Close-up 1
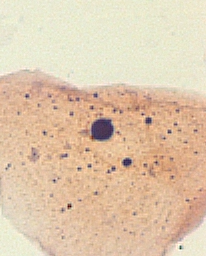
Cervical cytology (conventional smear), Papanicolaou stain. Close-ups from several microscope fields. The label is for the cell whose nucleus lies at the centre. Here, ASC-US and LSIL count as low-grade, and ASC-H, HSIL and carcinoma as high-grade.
Classified as negative for intraepithelial lesion or malignancy (NILM).
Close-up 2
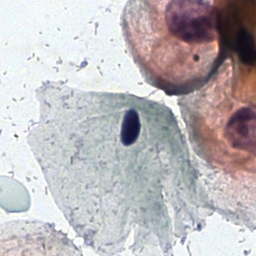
Seen here: negative for intraepithelial lesion or malignancy (NILM).
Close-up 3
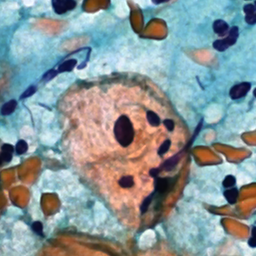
Seen here: negative for intraepithelial lesion or malignancy (NILM).
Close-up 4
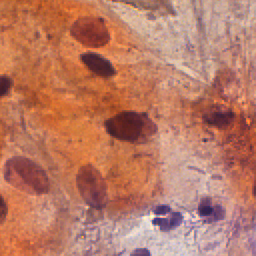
Interpretation: negative for intraepithelial lesion or malignancy (NILM).
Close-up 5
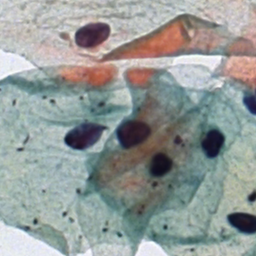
Classified as negative for intraepithelial lesion or malignancy (NILM).
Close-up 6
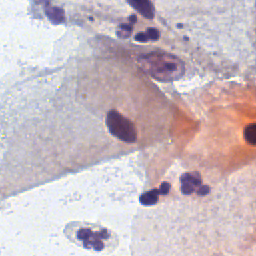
Seen here: negative for intraepithelial lesion or malignancy (NILM).
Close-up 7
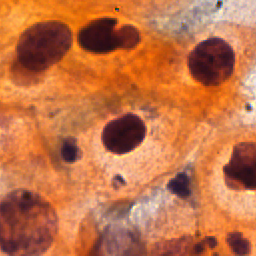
Atypical or low-grade squamous change (ASC-US or LSIL).
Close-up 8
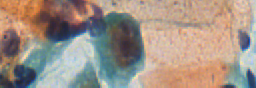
Interpretation: high-grade range, ASC-H to squamous cell carcinoma.